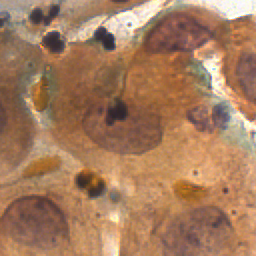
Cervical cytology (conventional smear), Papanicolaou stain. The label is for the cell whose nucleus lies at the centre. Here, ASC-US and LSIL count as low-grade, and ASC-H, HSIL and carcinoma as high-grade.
Grade: atypical or low-grade squamous change (ASC-US or LSIL)